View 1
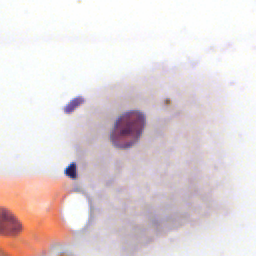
Pap test, conventional preparation, light microscopy.
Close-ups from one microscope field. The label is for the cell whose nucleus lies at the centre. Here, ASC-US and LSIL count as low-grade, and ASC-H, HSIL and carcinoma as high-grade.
Grade: negative for intraepithelial lesion or malignancy (NILM)
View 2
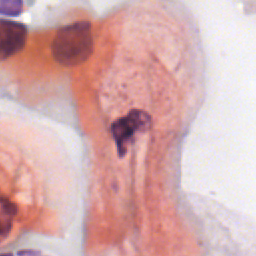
Grade: low-grade (ASC-US or LSIL)
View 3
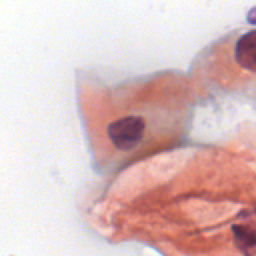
Grade: negative for intraepithelial lesion or malignancy (NILM)